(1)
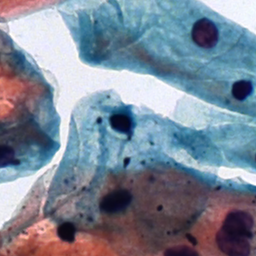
Cervical cytology (conventional smear), Papanicolaou stain.
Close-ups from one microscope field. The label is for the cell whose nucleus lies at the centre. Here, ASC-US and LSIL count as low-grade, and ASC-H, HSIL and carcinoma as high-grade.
Interpretation: negative for intraepithelial lesion or malignancy (NILM).
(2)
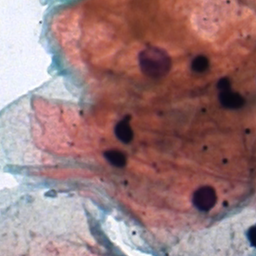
Negative for intraepithelial lesion or malignancy (NILM).
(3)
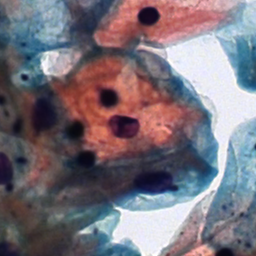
Negative for intraepithelial lesion or malignancy (NILM).